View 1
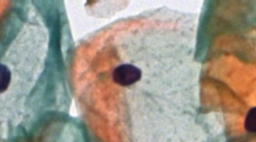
Cervical cytology (conventional smear), Papanicolaou stain.
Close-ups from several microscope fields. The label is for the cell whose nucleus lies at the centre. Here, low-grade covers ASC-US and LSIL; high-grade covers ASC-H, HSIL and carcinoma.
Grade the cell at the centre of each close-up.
Read as negative (NILM).
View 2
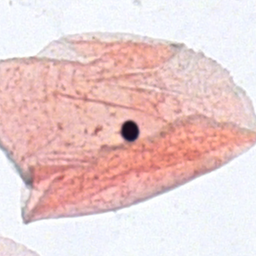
Classified as negative (NILM).
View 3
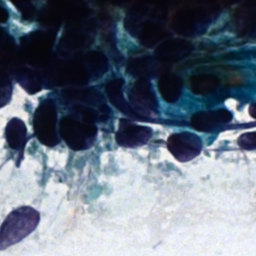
Read as high-grade.
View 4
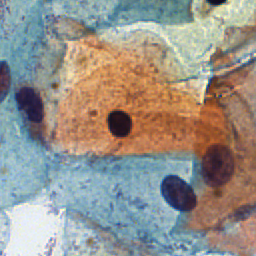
Classified as negative (NILM).
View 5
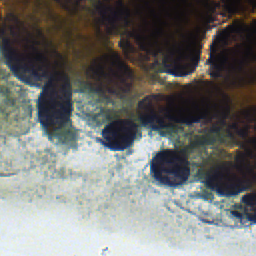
Classified as high-grade.